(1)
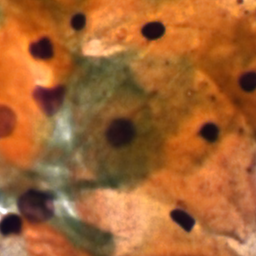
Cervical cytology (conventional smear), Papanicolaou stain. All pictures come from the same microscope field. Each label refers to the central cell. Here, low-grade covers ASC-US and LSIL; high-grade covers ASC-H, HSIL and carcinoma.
Seen here: negative for intraepithelial lesion or malignancy (NILM).
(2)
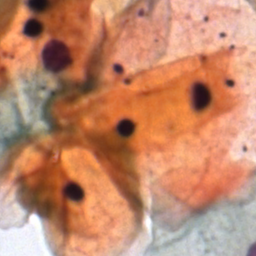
Read as negative for intraepithelial lesion or malignancy (NILM).